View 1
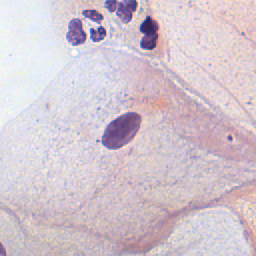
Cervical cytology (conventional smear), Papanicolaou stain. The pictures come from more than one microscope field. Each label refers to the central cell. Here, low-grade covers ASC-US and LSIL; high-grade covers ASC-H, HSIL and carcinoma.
Negative for intraepithelial lesion or malignancy (NILM).
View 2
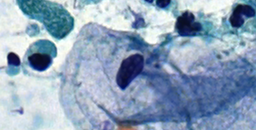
Classified as negative for intraepithelial lesion or malignancy (NILM).
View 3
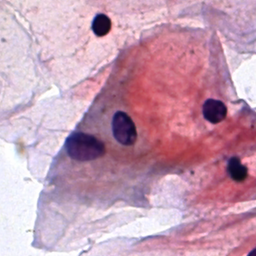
Negative for intraepithelial lesion or malignancy (NILM).
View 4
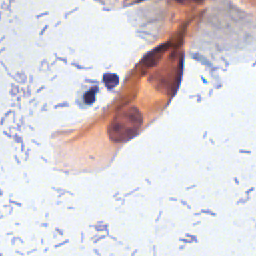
Seen here: atypical or low-grade squamous change (ASC-US or LSIL).
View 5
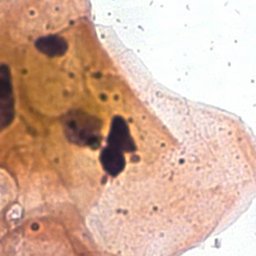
Classified as atypical or low-grade squamous change (ASC-US or LSIL).